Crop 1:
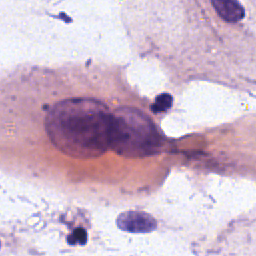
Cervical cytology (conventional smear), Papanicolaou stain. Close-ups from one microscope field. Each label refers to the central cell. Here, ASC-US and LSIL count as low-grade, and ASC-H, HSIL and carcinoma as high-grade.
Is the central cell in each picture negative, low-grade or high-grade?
Read as low-grade.
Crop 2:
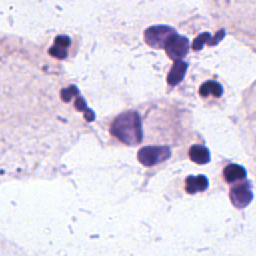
Interpretation: negative (NILM).
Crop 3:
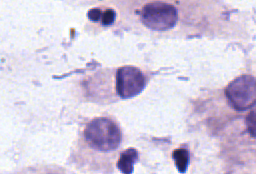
Classified as negative (NILM).
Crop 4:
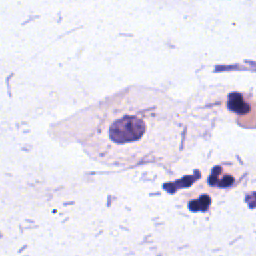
Seen here: negative (NILM).